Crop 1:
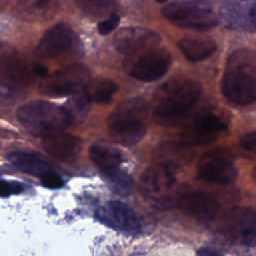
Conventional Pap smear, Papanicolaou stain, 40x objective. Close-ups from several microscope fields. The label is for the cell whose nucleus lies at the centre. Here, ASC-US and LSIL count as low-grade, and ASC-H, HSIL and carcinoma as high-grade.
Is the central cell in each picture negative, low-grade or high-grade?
Seen here: high-grade.
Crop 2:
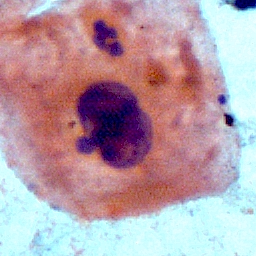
Read as low-grade.
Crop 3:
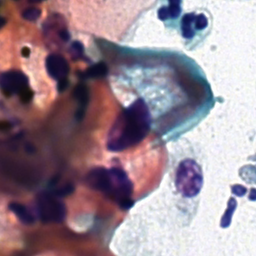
Read as low-grade.
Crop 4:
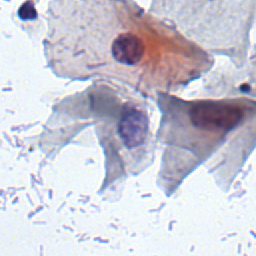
Classified as NILM.